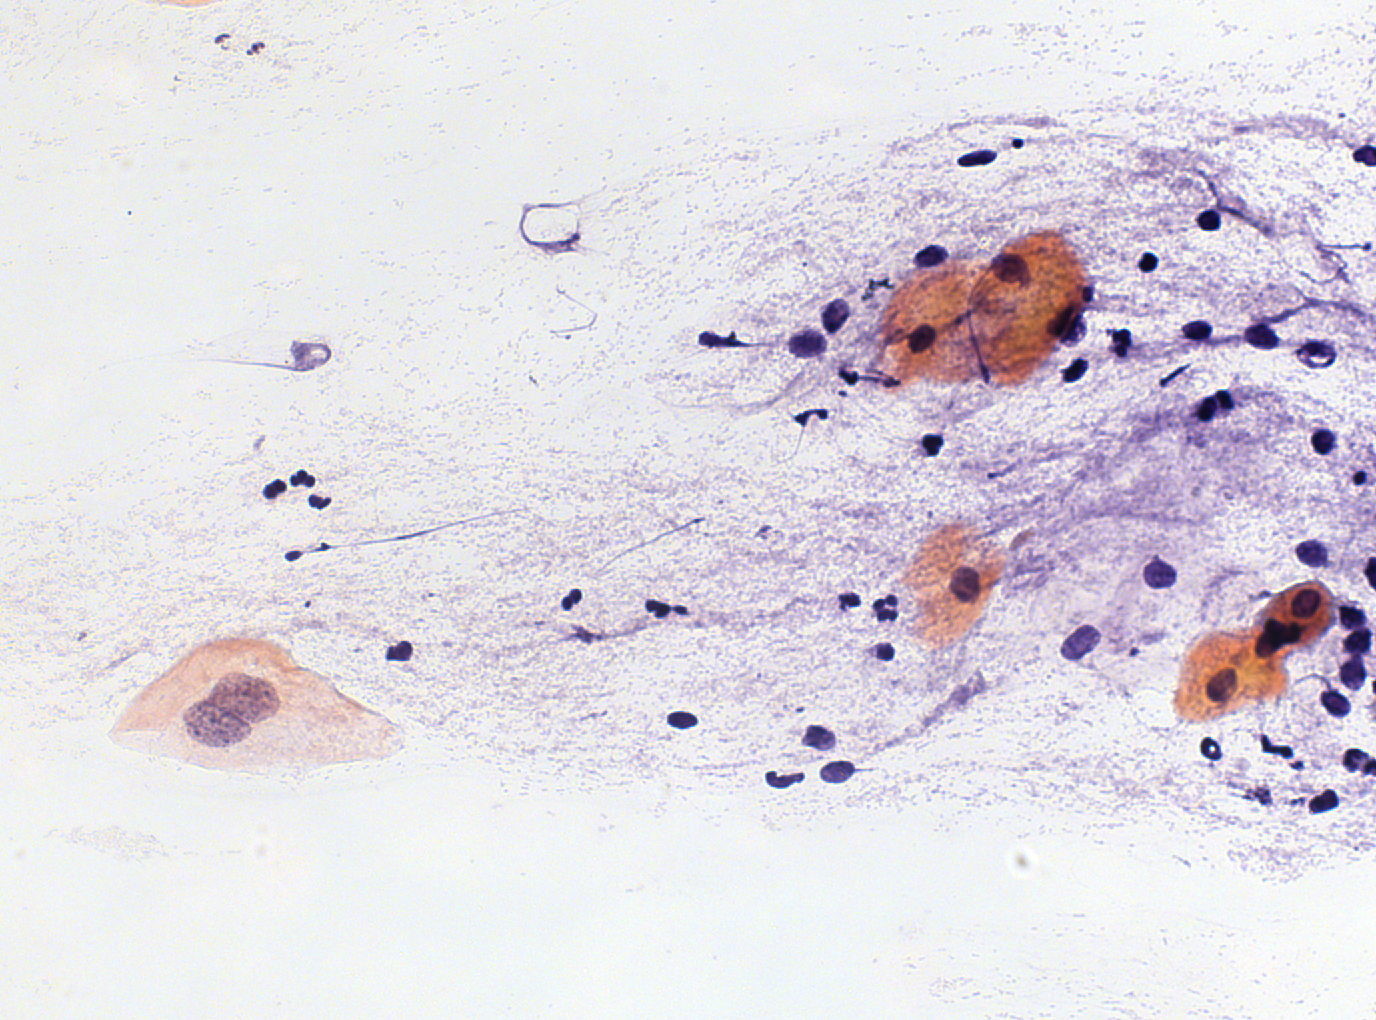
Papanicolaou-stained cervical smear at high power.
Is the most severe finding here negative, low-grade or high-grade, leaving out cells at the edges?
Atypical or low-grade squamous change (ASC-US or LSIL).
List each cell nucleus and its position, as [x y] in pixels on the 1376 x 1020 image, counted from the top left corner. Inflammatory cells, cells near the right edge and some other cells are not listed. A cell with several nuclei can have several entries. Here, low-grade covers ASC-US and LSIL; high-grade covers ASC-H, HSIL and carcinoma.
Low-grade range, ASC-US to LSIL: [248 691]; [215 721]
Negative for intraepithelial lesion or malignancy (NILM): [1017 264]; [927 334]; [977 593]; [1214 684]
Listed nuclei by grade: 4 NILM and 2 low-grade.